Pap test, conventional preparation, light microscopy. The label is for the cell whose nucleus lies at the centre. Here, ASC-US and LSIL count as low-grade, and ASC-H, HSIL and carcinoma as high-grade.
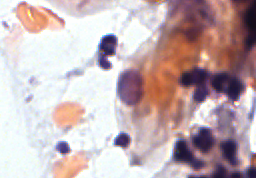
{"grade": "NILM"}